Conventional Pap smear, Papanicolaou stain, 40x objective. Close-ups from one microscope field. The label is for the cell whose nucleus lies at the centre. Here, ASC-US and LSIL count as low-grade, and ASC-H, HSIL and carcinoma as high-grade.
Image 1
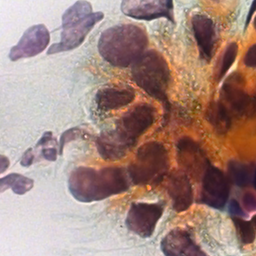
Grade: high-grade range, ASC-H to squamous cell carcinoma
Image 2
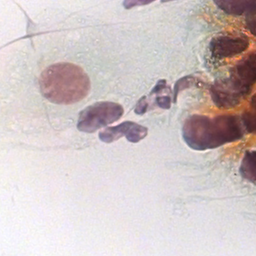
Grade: high-grade range, ASC-H to squamous cell carcinoma
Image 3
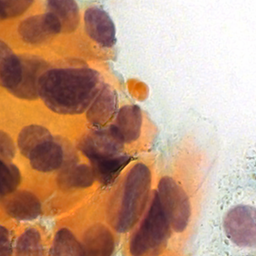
Grade: high-grade range, ASC-H to squamous cell carcinoma
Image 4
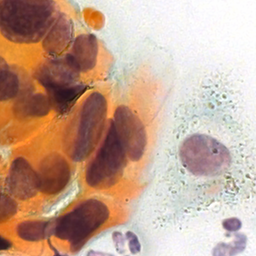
Grade: high-grade range, ASC-H to squamous cell carcinoma